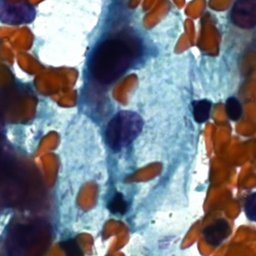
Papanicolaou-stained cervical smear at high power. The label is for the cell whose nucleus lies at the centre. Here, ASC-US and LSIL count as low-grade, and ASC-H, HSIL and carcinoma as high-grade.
Read as negative (NILM).